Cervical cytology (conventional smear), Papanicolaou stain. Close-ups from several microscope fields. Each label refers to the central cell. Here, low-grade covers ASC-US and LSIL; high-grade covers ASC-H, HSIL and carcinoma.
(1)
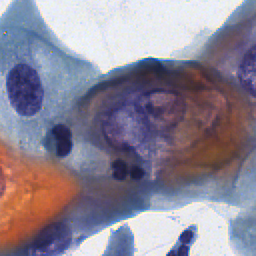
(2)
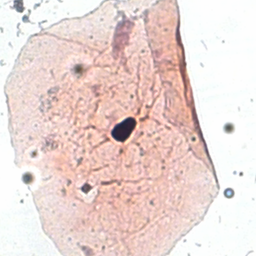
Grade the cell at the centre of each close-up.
Image 1: atypical or low-grade squamous change (ASC-US or LSIL)
Image 2: negative (NILM)